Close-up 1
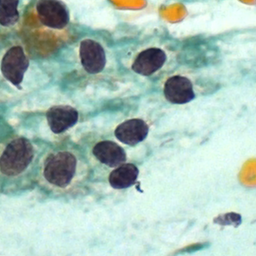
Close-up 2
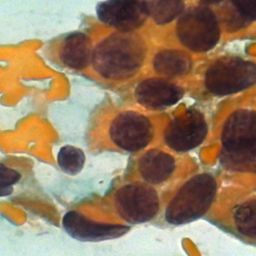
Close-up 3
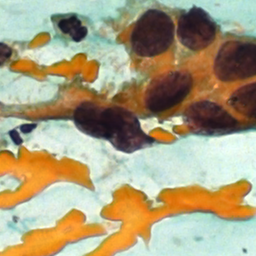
Pap test, conventional preparation, light microscopy.
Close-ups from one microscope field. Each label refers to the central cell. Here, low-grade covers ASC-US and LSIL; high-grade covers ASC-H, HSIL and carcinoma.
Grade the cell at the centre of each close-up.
Close-up 1: negative for intraepithelial lesion or malignancy (NILM)
Close-up 2: high-grade range, ASC-H to squamous cell carcinoma
Close-up 3: high-grade range, ASC-H to squamous cell carcinoma